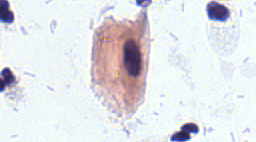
Papanicolaou-stained cervical smear at high power.
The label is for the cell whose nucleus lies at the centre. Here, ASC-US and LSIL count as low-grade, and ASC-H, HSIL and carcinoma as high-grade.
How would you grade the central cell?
Interpretation: negative for intraepithelial lesion or malignancy (NILM).